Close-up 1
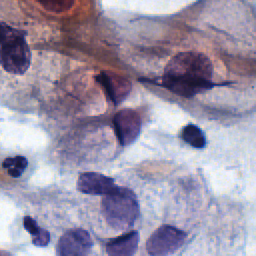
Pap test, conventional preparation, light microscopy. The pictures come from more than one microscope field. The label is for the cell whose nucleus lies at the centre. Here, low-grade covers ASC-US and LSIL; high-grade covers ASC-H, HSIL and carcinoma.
Grade: negative for intraepithelial lesion or malignancy (NILM)
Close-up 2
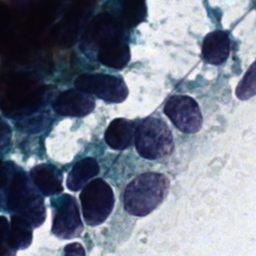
Grade: high-grade (ASC-H or worse)
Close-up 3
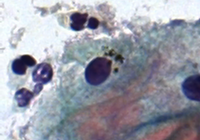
Grade: negative for intraepithelial lesion or malignancy (NILM)
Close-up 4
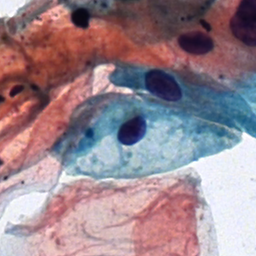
Grade: negative for intraepithelial lesion or malignancy (NILM)